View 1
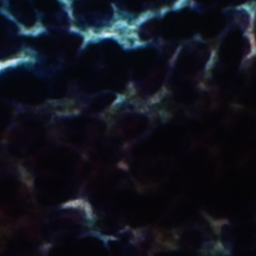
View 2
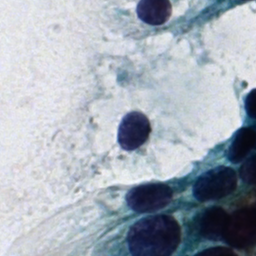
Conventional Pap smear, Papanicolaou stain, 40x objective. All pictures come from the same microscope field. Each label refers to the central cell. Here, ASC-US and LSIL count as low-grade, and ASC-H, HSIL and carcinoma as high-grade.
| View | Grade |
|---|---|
| 1 | high-grade squamous abnormality (ASC-H, HSIL or carcinoma) |
| 2 | high-grade squamous abnormality (ASC-H, HSIL or carcinoma) |